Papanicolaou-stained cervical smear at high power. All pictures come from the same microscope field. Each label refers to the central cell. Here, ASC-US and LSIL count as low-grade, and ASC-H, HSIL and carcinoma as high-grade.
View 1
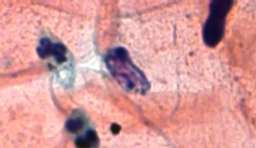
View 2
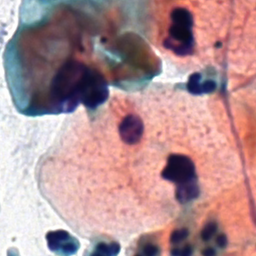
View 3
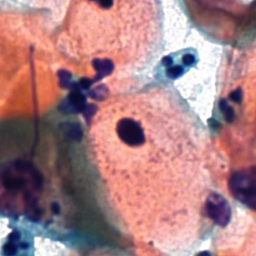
View 1: low-grade range, ASC-US to LSIL
View 2: NILM
View 3: NILM